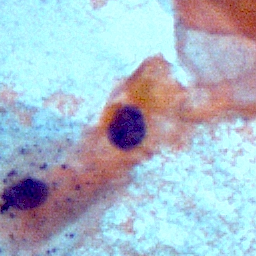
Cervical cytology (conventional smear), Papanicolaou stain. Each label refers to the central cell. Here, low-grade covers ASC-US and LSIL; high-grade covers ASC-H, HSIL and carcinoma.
Interpretation: low-grade (ASC-US or LSIL).